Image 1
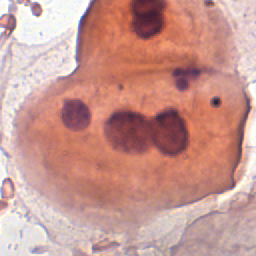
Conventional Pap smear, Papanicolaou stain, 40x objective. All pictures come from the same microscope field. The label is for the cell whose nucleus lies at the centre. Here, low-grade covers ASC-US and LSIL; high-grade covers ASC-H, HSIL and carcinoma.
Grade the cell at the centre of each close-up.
Low-grade.
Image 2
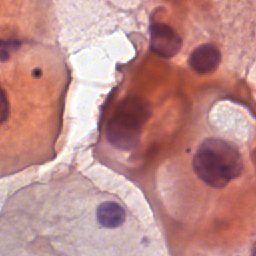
Low-grade.
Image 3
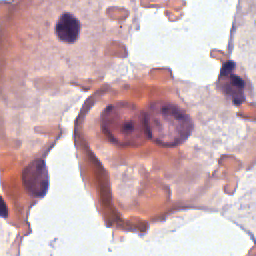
Classified as low-grade.
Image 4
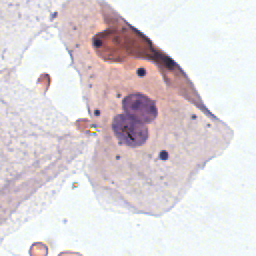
Interpretation: low-grade.
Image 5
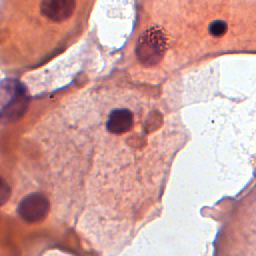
NILM.
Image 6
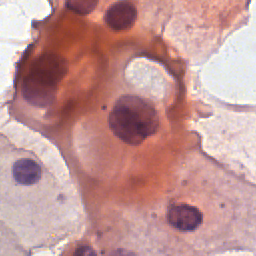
Interpretation: low-grade.
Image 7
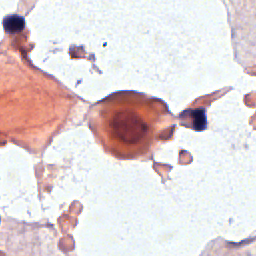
Seen here: NILM.
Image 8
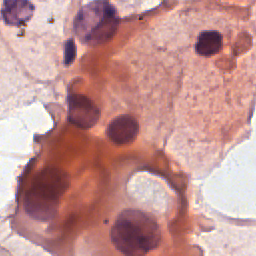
Interpretation: NILM.